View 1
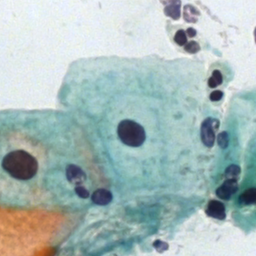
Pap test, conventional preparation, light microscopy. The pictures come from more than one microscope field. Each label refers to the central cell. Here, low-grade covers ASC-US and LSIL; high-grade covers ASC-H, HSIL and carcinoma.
Classified as NILM.
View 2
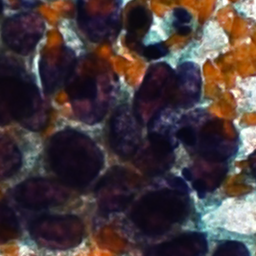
Classified as high-grade squamous abnormality (ASC-H, HSIL or carcinoma).
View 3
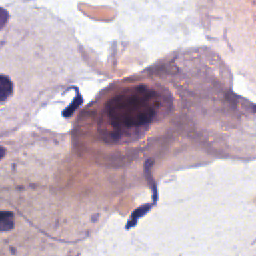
Atypical or low-grade squamous change (ASC-US or LSIL).
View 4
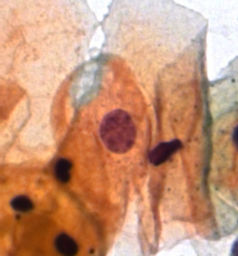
Classified as atypical or low-grade squamous change (ASC-US or LSIL).